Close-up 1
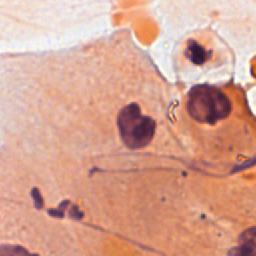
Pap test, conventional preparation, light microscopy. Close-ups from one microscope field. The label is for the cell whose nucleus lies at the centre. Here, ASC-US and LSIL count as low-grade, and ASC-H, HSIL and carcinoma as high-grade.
Read as atypical or low-grade squamous change (ASC-US or LSIL).
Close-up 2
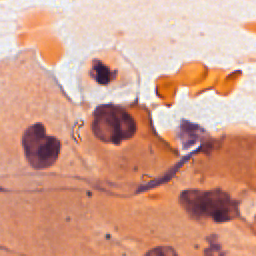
Read as atypical or low-grade squamous change (ASC-US or LSIL).
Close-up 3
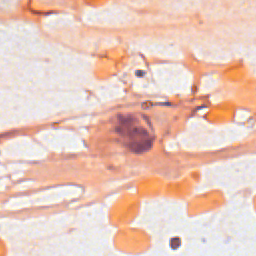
Interpretation: atypical or low-grade squamous change (ASC-US or LSIL).
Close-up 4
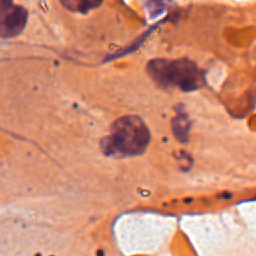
Classified as atypical or low-grade squamous change (ASC-US or LSIL).